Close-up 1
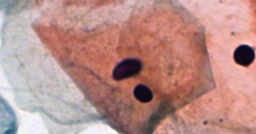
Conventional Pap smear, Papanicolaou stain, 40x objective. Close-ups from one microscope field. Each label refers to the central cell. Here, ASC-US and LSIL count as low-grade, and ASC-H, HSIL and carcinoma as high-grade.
Read as negative (NILM).
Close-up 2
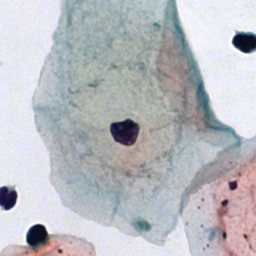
Classified as negative (NILM).
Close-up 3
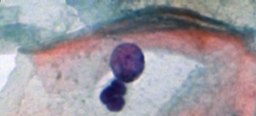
Classified as negative (NILM).
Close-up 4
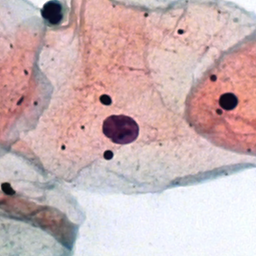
Interpretation: negative (NILM).